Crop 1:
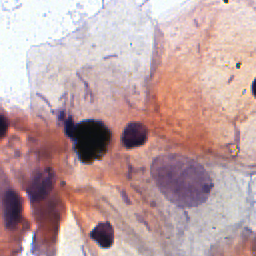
Cervical cytology (conventional smear), Papanicolaou stain.
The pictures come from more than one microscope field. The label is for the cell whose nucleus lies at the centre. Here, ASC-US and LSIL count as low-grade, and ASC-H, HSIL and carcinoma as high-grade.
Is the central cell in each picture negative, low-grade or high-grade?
Negative (NILM).
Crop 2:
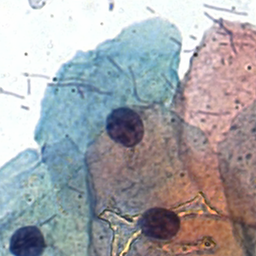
Read as negative (NILM).
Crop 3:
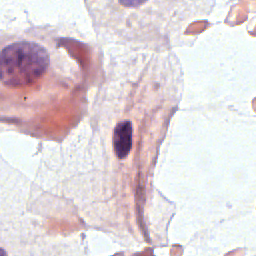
Seen here: negative (NILM).
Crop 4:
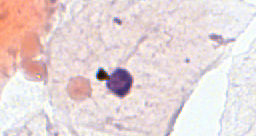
Negative (NILM).
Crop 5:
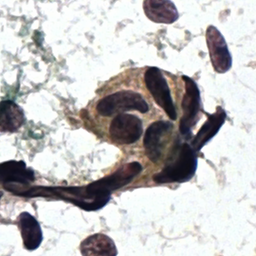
Seen here: high-grade (ASC-H or worse).
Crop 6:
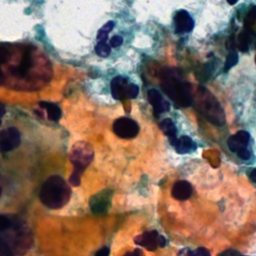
Read as low-grade range, ASC-US to LSIL.
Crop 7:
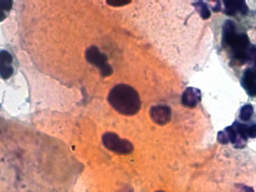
Seen here: low-grade range, ASC-US to LSIL.
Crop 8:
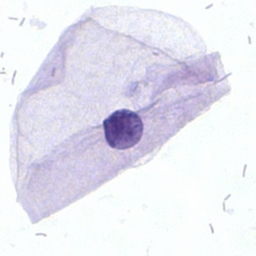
Seen here: negative (NILM).